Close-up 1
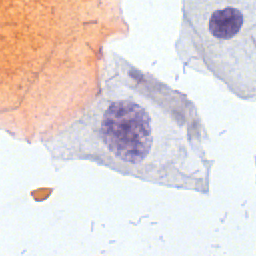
Pap test, conventional preparation, light microscopy.
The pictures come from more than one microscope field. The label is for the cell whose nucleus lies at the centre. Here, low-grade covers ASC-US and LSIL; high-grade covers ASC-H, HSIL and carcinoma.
Classified as low-grade range, ASC-US to LSIL.
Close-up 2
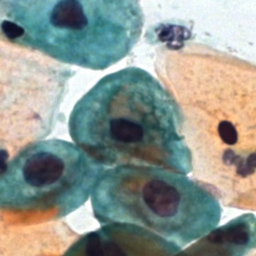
Negative (NILM).
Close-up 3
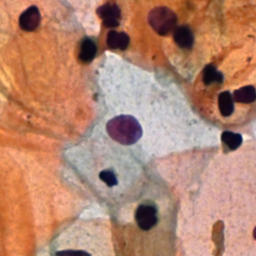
Interpretation: negative (NILM).
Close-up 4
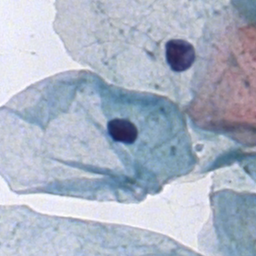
Seen here: negative (NILM).
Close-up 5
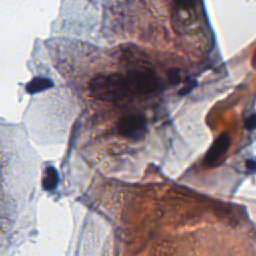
Seen here: negative (NILM).
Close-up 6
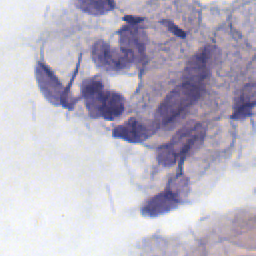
Interpretation: negative (NILM).
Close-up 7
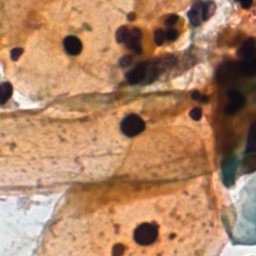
Negative (NILM).
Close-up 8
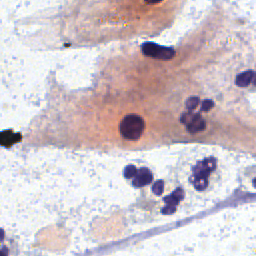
Seen here: negative (NILM).